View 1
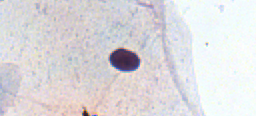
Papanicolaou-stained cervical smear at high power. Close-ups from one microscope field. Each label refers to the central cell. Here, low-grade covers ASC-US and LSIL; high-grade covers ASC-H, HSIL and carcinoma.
{"grade": "NILM"}
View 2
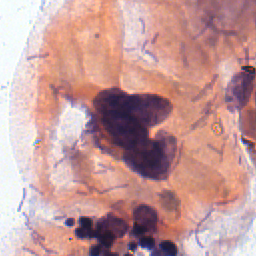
{"grade": "low-grade"}
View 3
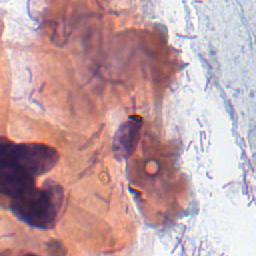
{"grade": "NILM"}